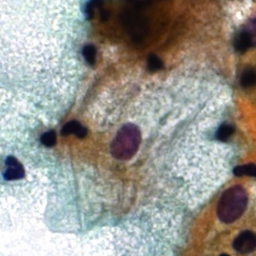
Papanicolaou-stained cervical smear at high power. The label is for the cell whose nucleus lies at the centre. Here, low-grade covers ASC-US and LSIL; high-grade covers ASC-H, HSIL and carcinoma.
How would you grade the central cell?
Read as atypical or low-grade squamous change (ASC-US or LSIL).